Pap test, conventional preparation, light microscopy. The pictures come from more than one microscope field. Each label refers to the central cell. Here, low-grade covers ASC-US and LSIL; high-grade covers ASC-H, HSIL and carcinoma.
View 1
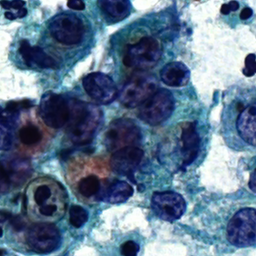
Grade: high-grade squamous abnormality (ASC-H, HSIL or carcinoma)
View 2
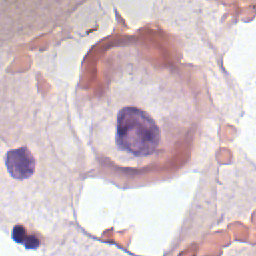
Grade: low-grade
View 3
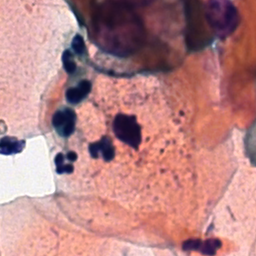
Grade: negative (NILM)
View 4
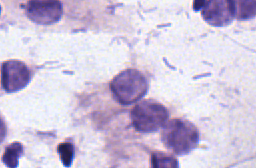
Grade: negative (NILM)